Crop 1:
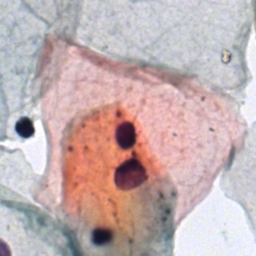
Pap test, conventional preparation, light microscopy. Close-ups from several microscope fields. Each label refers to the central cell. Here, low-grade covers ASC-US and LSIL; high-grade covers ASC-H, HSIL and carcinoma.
Seen here: NILM.
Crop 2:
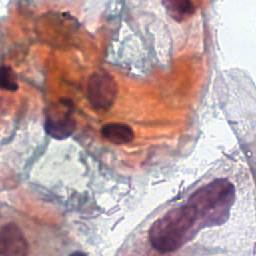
NILM.
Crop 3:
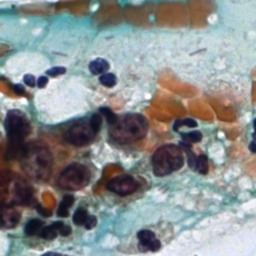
Seen here: high-grade (ASC-H or worse).